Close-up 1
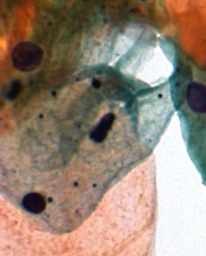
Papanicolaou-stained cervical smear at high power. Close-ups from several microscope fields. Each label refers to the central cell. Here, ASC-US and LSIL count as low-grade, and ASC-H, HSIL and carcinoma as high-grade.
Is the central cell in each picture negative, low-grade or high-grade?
Classified as negative for intraepithelial lesion or malignancy (NILM).
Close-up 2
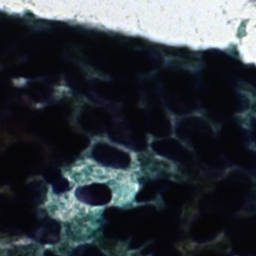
High-grade squamous abnormality (ASC-H, HSIL or carcinoma).
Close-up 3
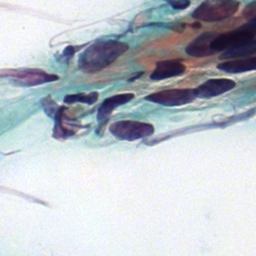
High-grade squamous abnormality (ASC-H, HSIL or carcinoma).
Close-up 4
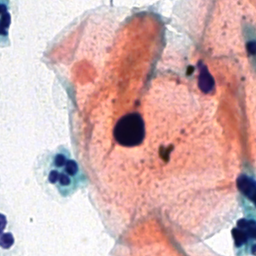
Read as negative for intraepithelial lesion or malignancy (NILM).